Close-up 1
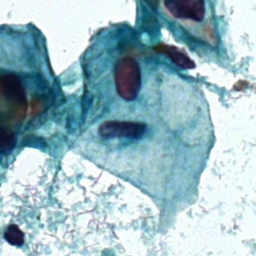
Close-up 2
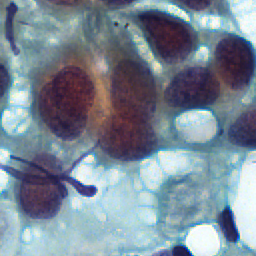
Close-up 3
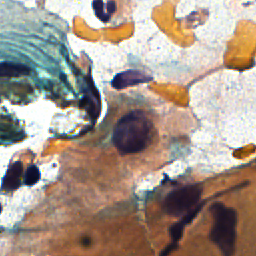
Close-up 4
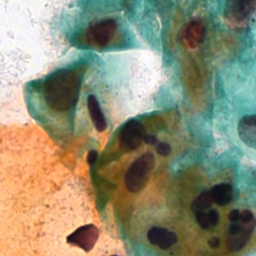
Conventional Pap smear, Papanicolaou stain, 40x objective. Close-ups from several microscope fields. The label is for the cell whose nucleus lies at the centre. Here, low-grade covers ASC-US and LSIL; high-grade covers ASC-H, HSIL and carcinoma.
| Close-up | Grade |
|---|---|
| 1 | negative (NILM) |
| 2 | high-grade |
| 3 | low-grade (ASC-US or LSIL) |
| 4 | negative (NILM) |